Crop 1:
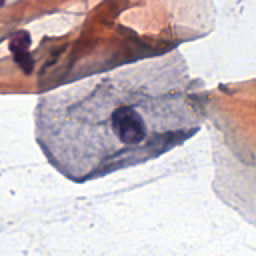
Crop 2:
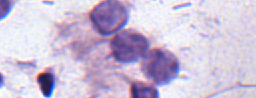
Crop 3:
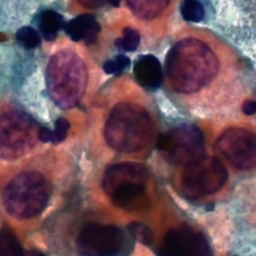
Pap test, conventional preparation, light microscopy.
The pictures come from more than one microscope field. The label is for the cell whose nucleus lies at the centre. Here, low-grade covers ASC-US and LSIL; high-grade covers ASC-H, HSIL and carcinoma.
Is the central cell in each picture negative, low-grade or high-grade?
Crop 1: NILM
Crop 2: NILM
Crop 3: high-grade squamous abnormality (ASC-H, HSIL or carcinoma)